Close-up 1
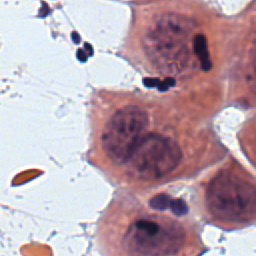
Papanicolaou-stained cervical smear at high power.
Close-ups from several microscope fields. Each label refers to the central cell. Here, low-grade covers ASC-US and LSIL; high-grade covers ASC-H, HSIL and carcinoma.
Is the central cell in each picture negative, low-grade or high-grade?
Seen here: high-grade squamous abnormality (ASC-H, HSIL or carcinoma).
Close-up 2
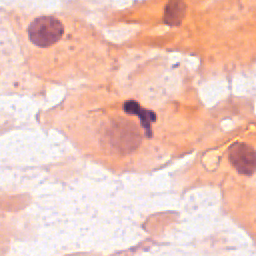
Classified as NILM.
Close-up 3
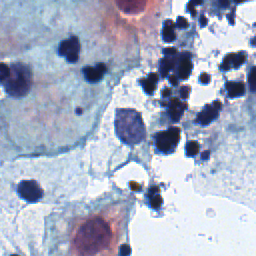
Read as NILM.
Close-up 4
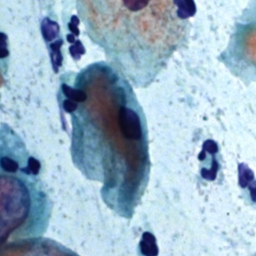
Seen here: NILM.
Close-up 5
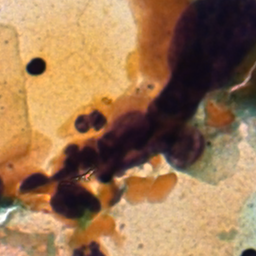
High-grade squamous abnormality (ASC-H, HSIL or carcinoma).
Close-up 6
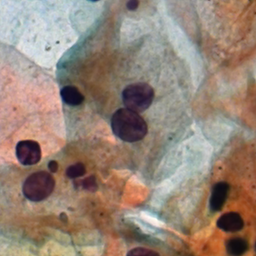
NILM.
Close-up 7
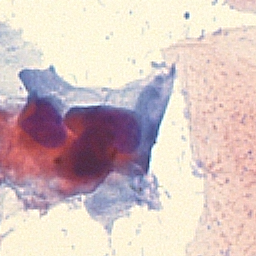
Read as low-grade (ASC-US or LSIL).
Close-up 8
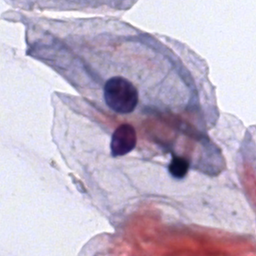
Seen here: NILM.